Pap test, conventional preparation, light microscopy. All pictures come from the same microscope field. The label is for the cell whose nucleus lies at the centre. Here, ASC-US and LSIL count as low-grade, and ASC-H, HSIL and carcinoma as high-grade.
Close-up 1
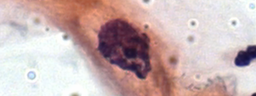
Read as low-grade.
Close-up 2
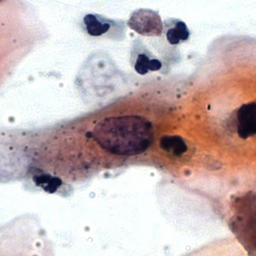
Low-grade.
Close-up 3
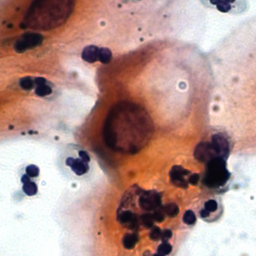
Read as low-grade.
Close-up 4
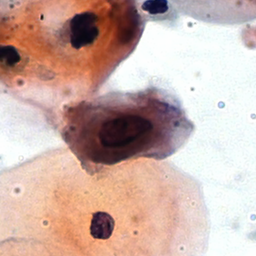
Classified as low-grade.
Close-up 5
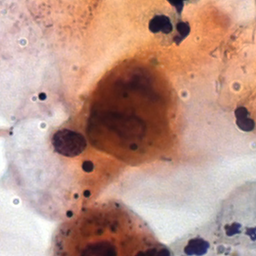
Read as negative for intraepithelial lesion or malignancy (NILM).
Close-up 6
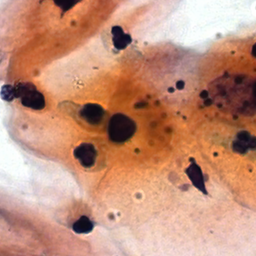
Negative for intraepithelial lesion or malignancy (NILM).
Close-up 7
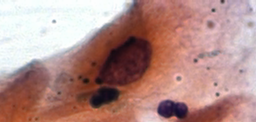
Classified as low-grade.
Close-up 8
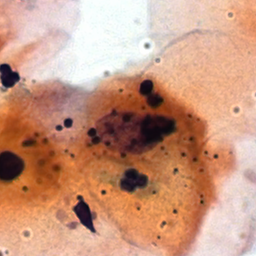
Low-grade.